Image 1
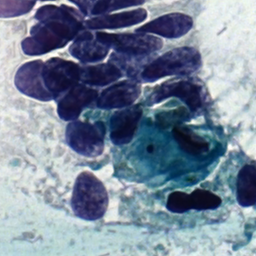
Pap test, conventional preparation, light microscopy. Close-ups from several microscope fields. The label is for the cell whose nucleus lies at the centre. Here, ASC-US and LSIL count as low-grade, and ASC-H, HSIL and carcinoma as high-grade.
Read as high-grade range, ASC-H to squamous cell carcinoma.
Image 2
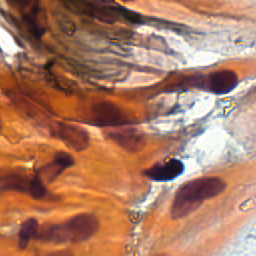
Low-grade range, ASC-US to LSIL.